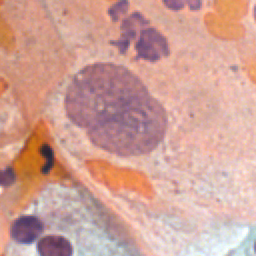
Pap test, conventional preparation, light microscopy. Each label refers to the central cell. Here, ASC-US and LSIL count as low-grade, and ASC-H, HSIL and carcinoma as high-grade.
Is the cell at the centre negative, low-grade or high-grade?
Read as atypical or low-grade squamous change (ASC-US or LSIL).